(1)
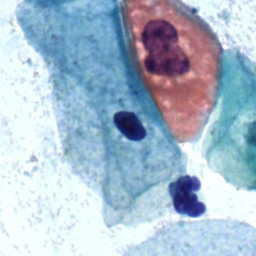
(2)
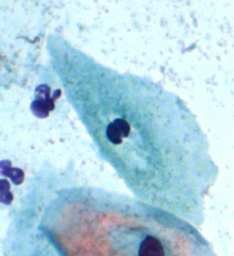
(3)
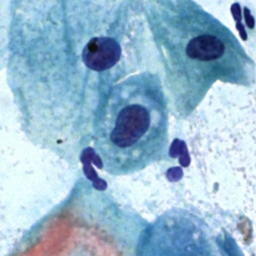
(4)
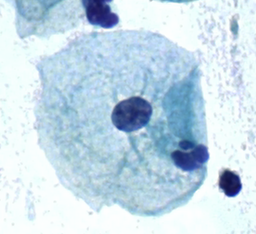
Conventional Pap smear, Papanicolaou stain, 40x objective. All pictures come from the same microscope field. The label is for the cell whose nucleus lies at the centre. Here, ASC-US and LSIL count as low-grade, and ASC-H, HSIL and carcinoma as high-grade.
Image 1: negative for intraepithelial lesion or malignancy (NILM)
Image 2: negative for intraepithelial lesion or malignancy (NILM)
Image 3: negative for intraepithelial lesion or malignancy (NILM)
Image 4: negative for intraepithelial lesion or malignancy (NILM)